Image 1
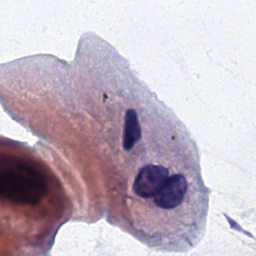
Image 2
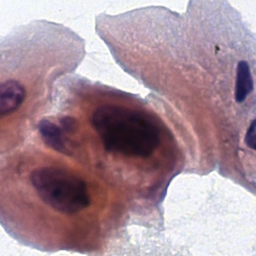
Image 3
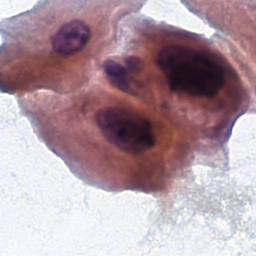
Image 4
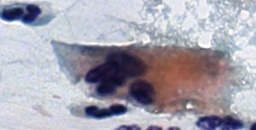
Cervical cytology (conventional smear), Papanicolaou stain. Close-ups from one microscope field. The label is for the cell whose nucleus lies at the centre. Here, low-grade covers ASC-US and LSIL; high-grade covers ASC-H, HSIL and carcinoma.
{"image_1": "NILM", "image_2": "low-grade", "image_3": "low-grade", "image_4": "NILM"}